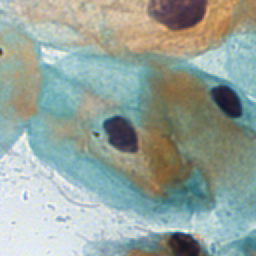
Pap test, conventional preparation, light microscopy.
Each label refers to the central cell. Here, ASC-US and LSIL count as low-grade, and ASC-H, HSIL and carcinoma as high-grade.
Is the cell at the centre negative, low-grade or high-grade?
Seen here: negative (NILM).